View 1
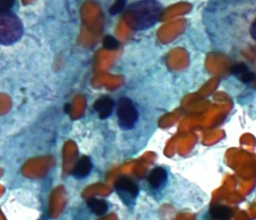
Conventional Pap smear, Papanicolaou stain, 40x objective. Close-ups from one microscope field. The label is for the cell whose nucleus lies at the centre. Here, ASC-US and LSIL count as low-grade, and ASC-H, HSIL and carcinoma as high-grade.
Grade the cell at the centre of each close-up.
Interpretation: NILM.
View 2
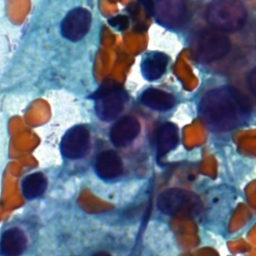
NILM.
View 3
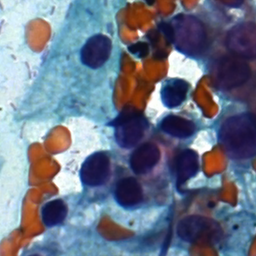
NILM.
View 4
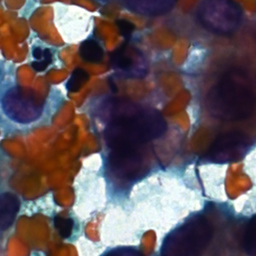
Classified as high-grade squamous abnormality (ASC-H, HSIL or carcinoma).
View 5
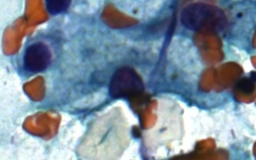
NILM.